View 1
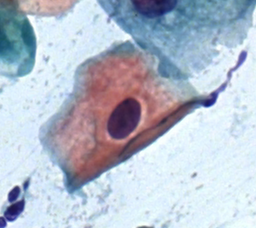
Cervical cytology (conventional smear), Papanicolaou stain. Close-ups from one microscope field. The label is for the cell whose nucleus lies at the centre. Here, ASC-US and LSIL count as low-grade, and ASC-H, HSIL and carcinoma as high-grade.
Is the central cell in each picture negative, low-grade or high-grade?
Read as NILM.
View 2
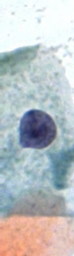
Interpretation: NILM.
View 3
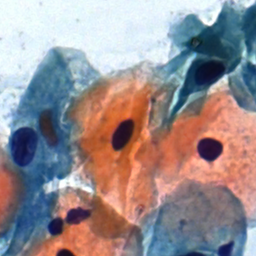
Seen here: NILM.
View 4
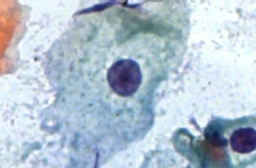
Classified as NILM.